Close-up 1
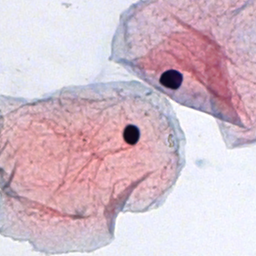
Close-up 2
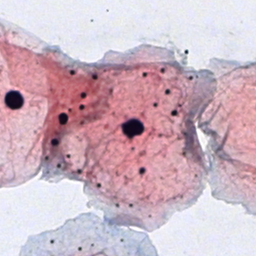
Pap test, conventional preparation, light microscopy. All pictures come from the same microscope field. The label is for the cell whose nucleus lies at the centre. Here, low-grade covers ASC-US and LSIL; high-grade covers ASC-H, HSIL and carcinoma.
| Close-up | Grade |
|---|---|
| 1 | NILM |
| 2 | NILM |